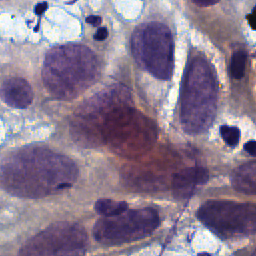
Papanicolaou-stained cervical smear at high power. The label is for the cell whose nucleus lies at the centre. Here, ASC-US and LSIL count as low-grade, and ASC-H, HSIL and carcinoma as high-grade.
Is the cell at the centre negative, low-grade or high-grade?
Classified as high-grade squamous abnormality (ASC-H, HSIL or carcinoma).